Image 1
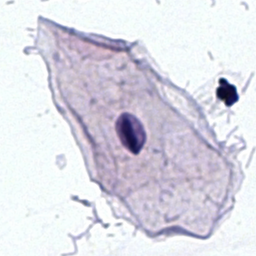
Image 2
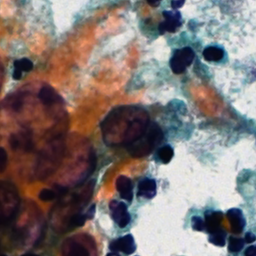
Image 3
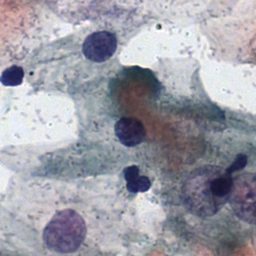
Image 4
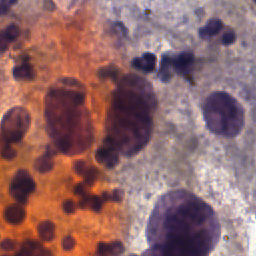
Papanicolaou-stained cervical smear at high power.
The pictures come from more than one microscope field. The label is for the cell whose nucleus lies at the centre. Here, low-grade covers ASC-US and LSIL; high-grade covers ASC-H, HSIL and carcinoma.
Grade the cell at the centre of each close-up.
Image 1: NILM
Image 2: high-grade squamous abnormality (ASC-H, HSIL or carcinoma)
Image 3: NILM
Image 4: low-grade (ASC-US or LSIL)